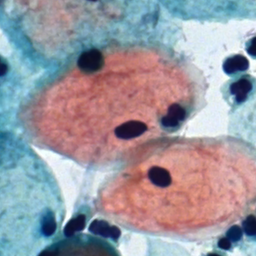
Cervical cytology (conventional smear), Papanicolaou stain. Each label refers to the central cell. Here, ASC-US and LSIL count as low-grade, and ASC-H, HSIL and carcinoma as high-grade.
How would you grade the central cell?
Interpretation: negative (NILM).